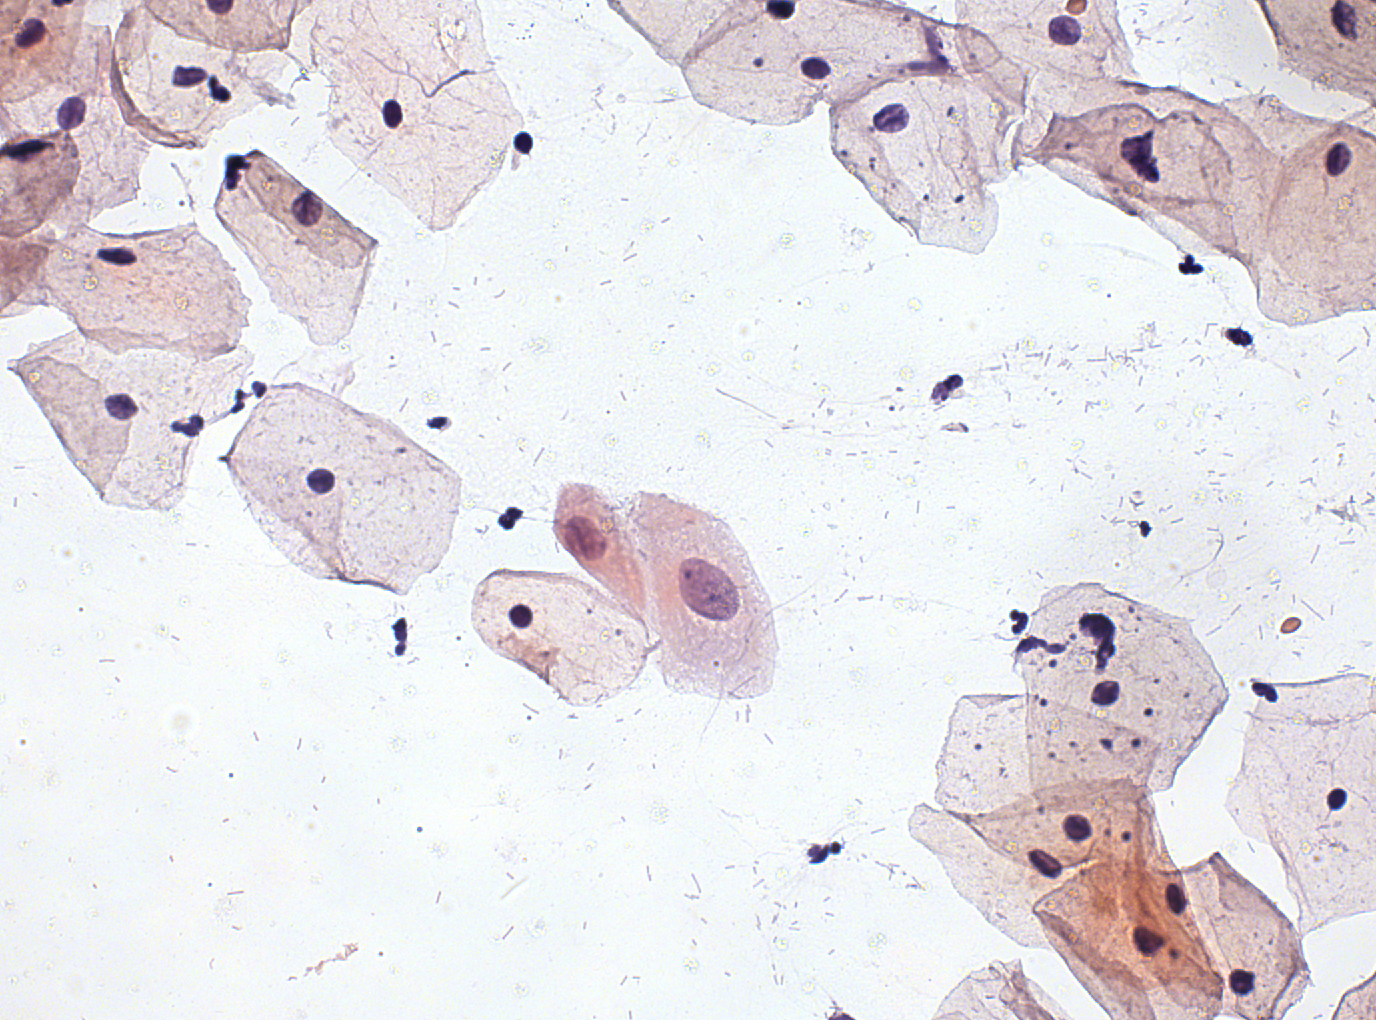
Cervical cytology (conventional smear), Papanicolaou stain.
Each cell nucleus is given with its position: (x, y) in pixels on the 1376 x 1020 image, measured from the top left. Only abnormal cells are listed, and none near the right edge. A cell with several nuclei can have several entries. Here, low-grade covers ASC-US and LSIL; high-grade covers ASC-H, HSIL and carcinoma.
Low-grade (ASC-US or LSIL) at (584, 535)
Low-grade (ASC-US or LSIL) at (708, 595)
Highest grade among these cells: low-grade (ASC-US or LSIL).